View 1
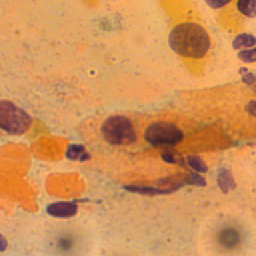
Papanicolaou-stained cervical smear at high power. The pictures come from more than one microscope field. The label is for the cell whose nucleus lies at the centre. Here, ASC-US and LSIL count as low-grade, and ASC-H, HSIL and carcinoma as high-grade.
Read as negative for intraepithelial lesion or malignancy (NILM).
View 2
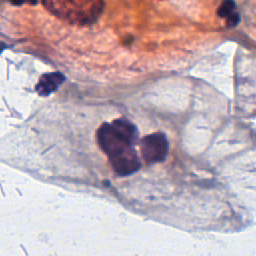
Negative for intraepithelial lesion or malignancy (NILM).
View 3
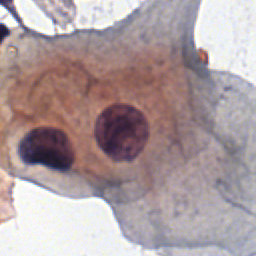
Seen here: low-grade.
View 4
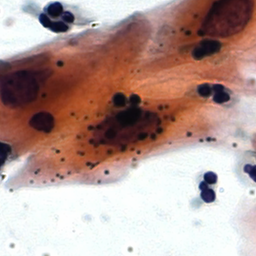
Seen here: low-grade.
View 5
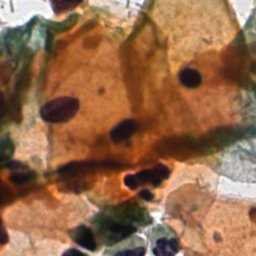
Classified as negative for intraepithelial lesion or malignancy (NILM).
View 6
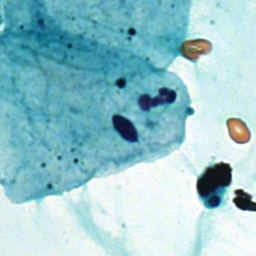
Classified as negative for intraepithelial lesion or malignancy (NILM).